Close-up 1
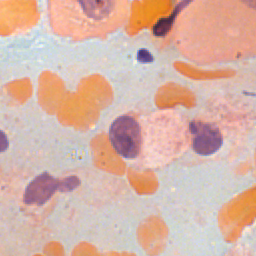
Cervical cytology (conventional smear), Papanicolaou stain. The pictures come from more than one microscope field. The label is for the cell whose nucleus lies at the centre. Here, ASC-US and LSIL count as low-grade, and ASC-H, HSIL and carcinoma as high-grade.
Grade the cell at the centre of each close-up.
Seen here: negative for intraepithelial lesion or malignancy (NILM).
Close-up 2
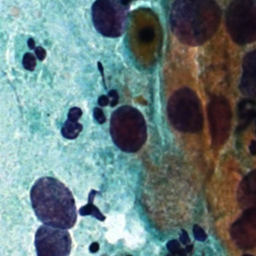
Seen here: high-grade.
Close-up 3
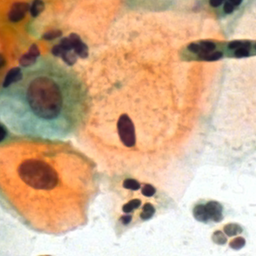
Read as negative for intraepithelial lesion or malignancy (NILM).
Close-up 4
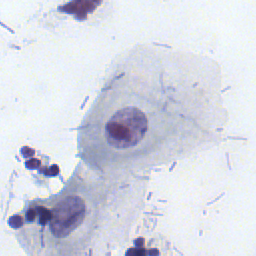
Read as negative for intraepithelial lesion or malignancy (NILM).